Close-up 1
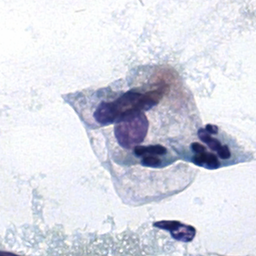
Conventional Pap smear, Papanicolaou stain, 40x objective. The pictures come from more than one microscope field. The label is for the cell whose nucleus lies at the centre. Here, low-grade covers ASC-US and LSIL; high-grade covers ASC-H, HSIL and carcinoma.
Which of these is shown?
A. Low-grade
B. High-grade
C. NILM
C. NILM
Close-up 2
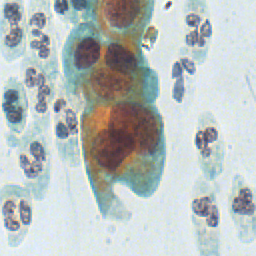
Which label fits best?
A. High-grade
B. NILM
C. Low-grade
A. High-grade
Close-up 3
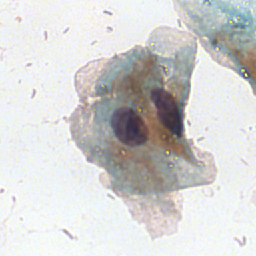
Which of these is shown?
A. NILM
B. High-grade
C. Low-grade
A. NILM